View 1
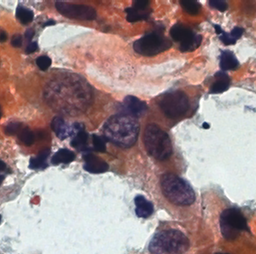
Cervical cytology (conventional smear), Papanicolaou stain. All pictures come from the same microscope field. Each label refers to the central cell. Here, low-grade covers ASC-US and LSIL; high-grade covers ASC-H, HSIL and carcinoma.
Interpretation: high-grade.
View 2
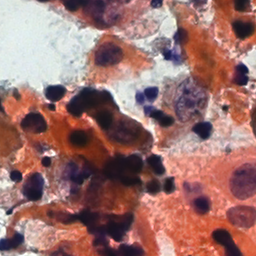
Classified as high-grade.
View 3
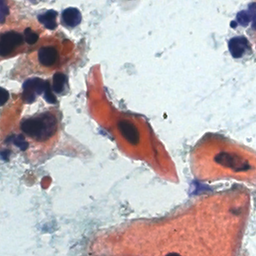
Read as high-grade.
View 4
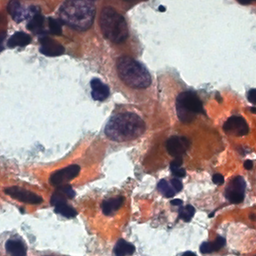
Seen here: high-grade.